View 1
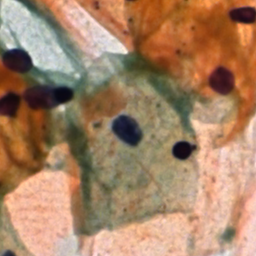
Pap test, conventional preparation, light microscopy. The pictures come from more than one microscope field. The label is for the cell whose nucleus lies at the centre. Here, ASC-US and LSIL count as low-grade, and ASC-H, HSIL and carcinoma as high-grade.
Classified as negative for intraepithelial lesion or malignancy (NILM).
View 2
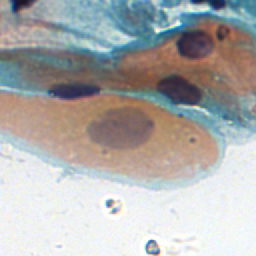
Atypical or low-grade squamous change (ASC-US or LSIL).
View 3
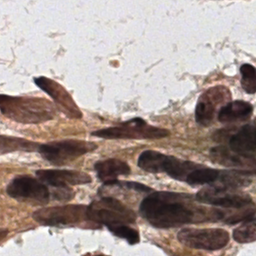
High-grade (ASC-H or worse).
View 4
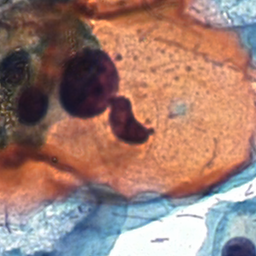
Atypical or low-grade squamous change (ASC-US or LSIL).
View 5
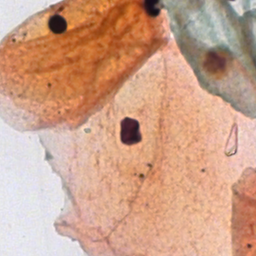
Negative for intraepithelial lesion or malignancy (NILM).
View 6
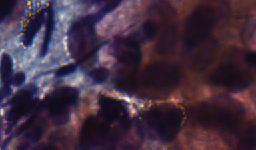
Interpretation: negative for intraepithelial lesion or malignancy (NILM).
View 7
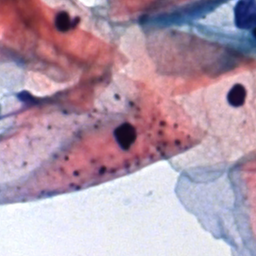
Read as negative for intraepithelial lesion or malignancy (NILM).
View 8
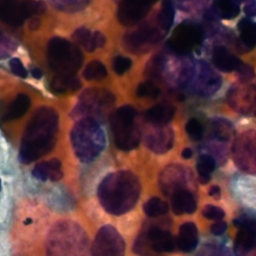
Read as high-grade (ASC-H or worse).